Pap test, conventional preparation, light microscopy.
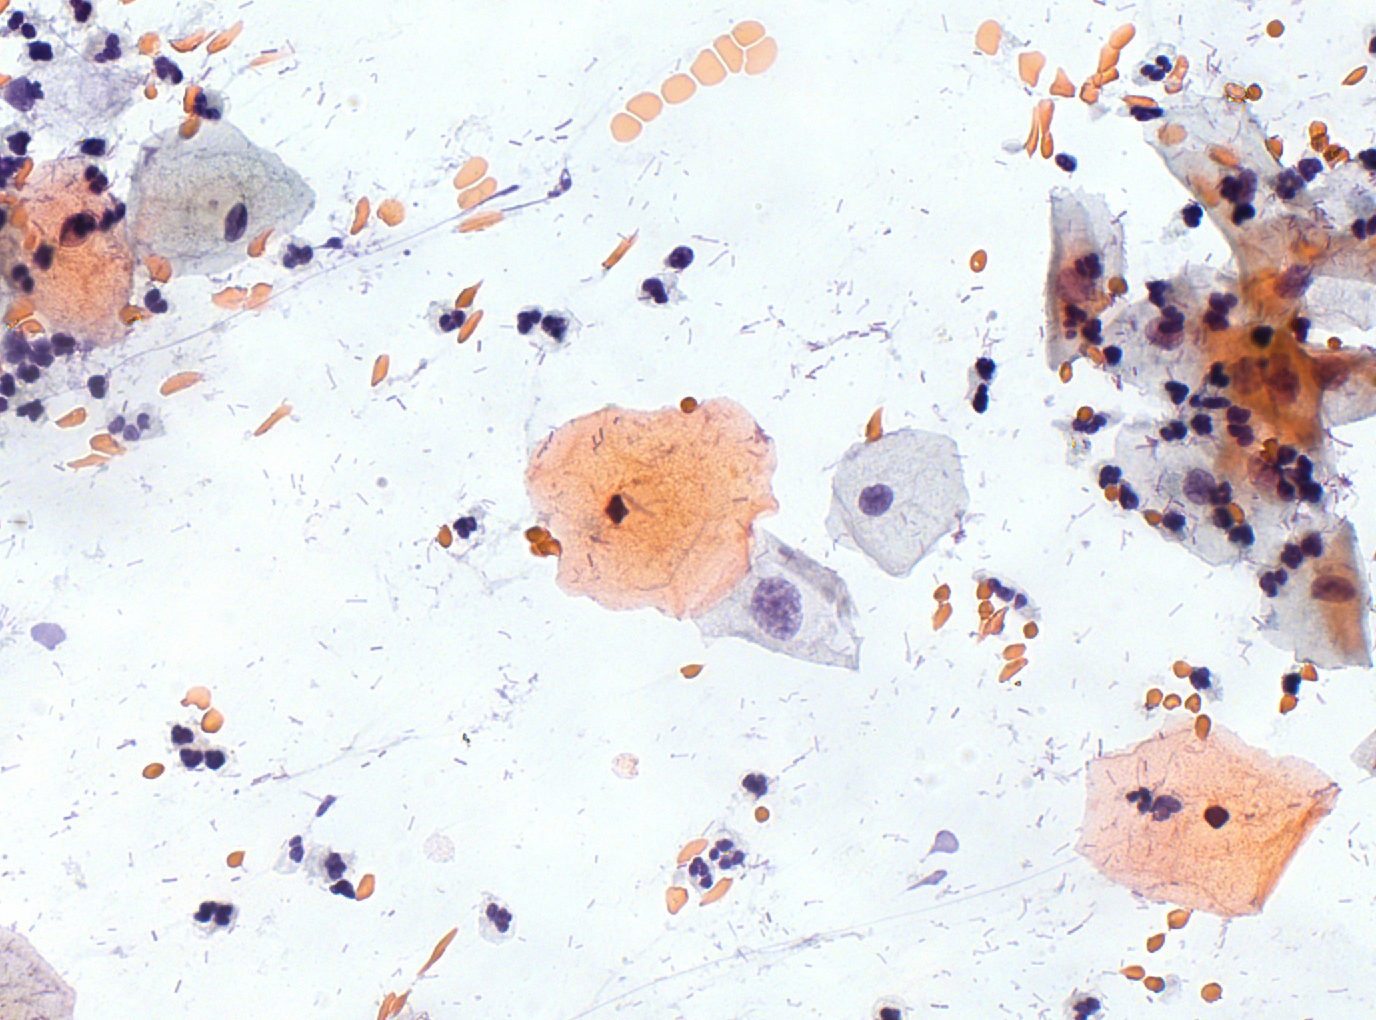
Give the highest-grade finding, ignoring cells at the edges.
Low-grade (ASC-US or LSIL).
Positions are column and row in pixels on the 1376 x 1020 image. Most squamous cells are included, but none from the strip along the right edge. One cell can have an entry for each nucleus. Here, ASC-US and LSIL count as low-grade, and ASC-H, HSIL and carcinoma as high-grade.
- column 235, row 225: NILM
- column 80, row 227: NILM
- column 1079, row 280: NILM
- column 1159, row 332: NILM
- column 1192, row 488: NILM
- column 883, row 499: NILM
- column 610, row 514: NILM
- column 778, row 605: low-grade
- column 1208, row 807: NILM